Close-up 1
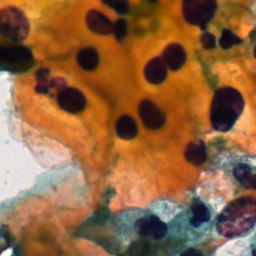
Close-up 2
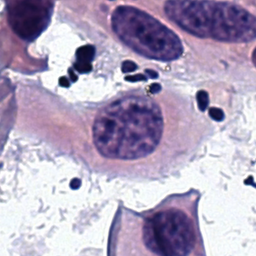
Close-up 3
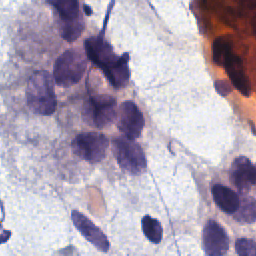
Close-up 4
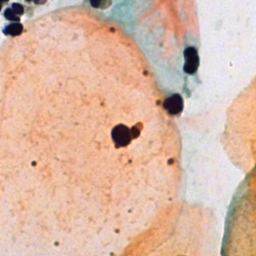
Papanicolaou-stained cervical smear at high power.
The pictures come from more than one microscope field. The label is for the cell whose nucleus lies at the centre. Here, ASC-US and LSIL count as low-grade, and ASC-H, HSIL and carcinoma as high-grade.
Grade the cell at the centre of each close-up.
Close-up 1: low-grade range, ASC-US to LSIL
Close-up 2: low-grade range, ASC-US to LSIL
Close-up 3: negative for intraepithelial lesion or malignancy (NILM)
Close-up 4: negative for intraepithelial lesion or malignancy (NILM)